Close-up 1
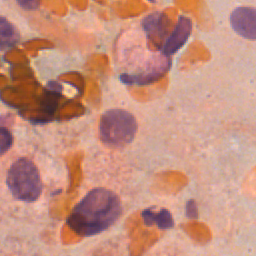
Papanicolaou-stained cervical smear at high power.
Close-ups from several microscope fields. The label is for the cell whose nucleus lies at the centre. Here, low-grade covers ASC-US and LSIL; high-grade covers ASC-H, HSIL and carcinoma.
Grade: negative (NILM)
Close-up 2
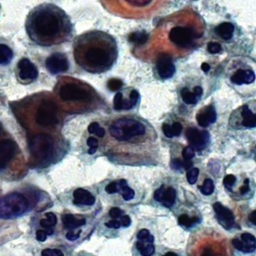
Grade: high-grade squamous abnormality (ASC-H, HSIL or carcinoma)
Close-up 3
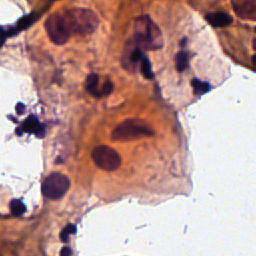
Grade: negative (NILM)